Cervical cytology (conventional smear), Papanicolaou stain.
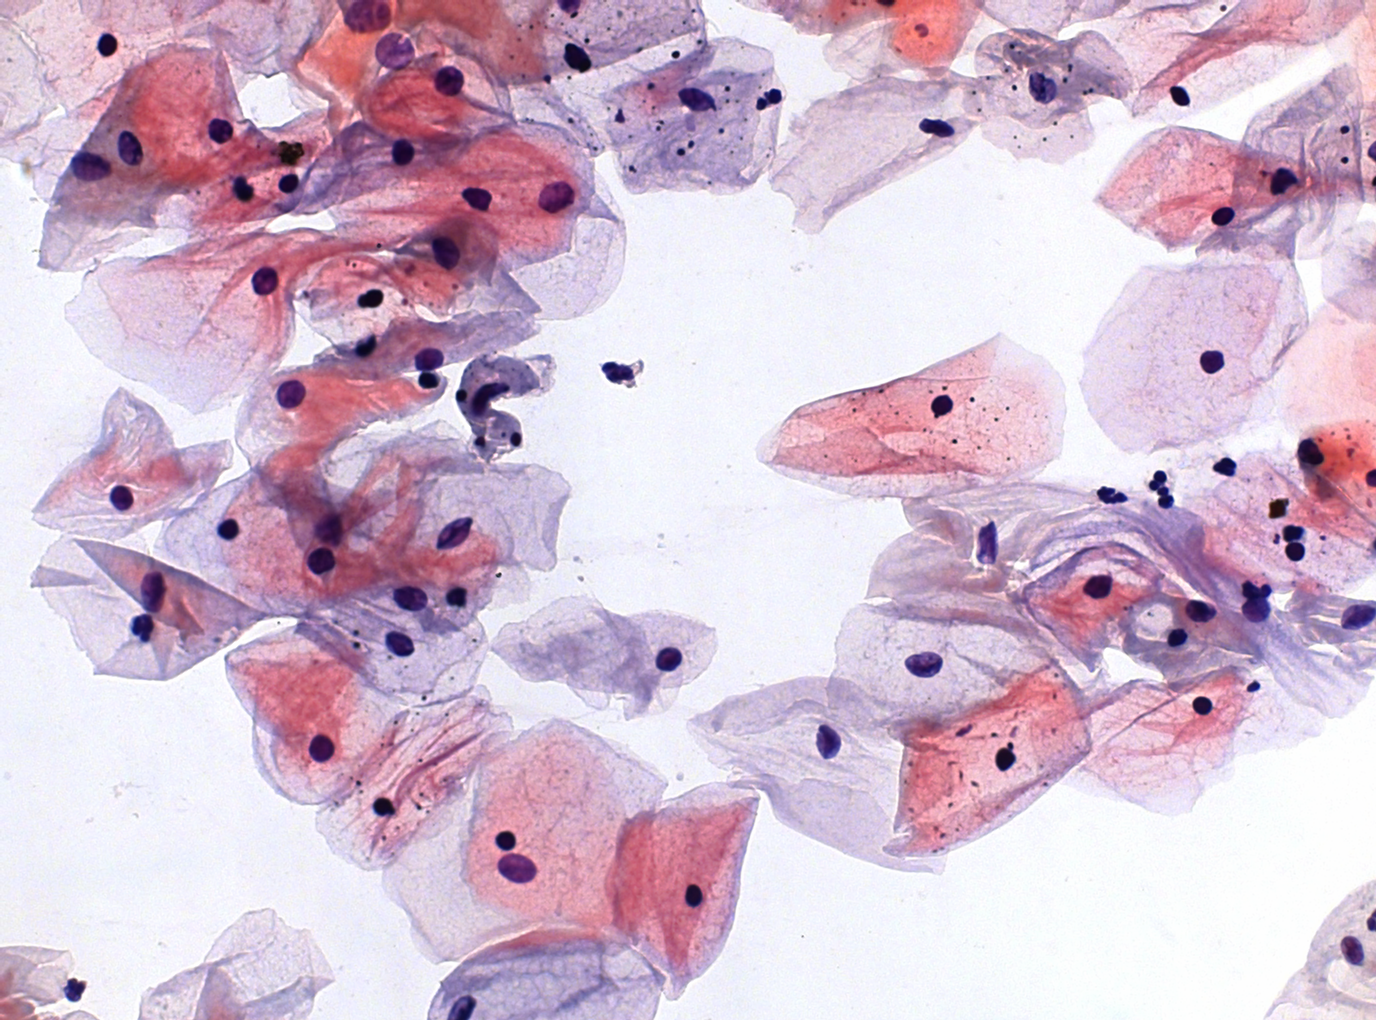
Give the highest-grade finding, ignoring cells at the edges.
NILM.
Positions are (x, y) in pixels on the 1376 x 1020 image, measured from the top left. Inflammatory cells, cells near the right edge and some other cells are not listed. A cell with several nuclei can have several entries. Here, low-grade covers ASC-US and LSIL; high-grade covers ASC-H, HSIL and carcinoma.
Negative (NILM): (370, 13); (105, 45); (397, 47); (454, 85); (1037, 89); (1181, 89); (698, 103); (949, 124); (220, 128); (134, 148); (415, 152); (85, 165); (294, 183); (553, 200); (487, 202); (1222, 209); (269, 275); (379, 297); (1215, 358); (425, 360); (297, 392); (942, 405); (117, 491); (458, 525); (329, 526); (232, 532); (987, 548); (330, 557); (150, 584); (1103, 594); (415, 597); (1174, 630); (402, 641); (672, 657); (930, 661); (1197, 696); (830, 741); (327, 750); (1000, 750); (389, 802); (508, 842); (523, 860); (692, 891); (461, 1007)
Listed nuclei by grade: 44 NILM.